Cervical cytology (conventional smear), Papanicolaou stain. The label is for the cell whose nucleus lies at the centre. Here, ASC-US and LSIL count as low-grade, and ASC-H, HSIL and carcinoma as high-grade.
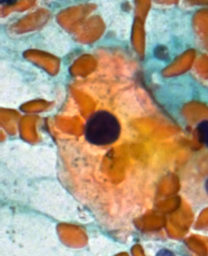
Classified as negative (NILM).